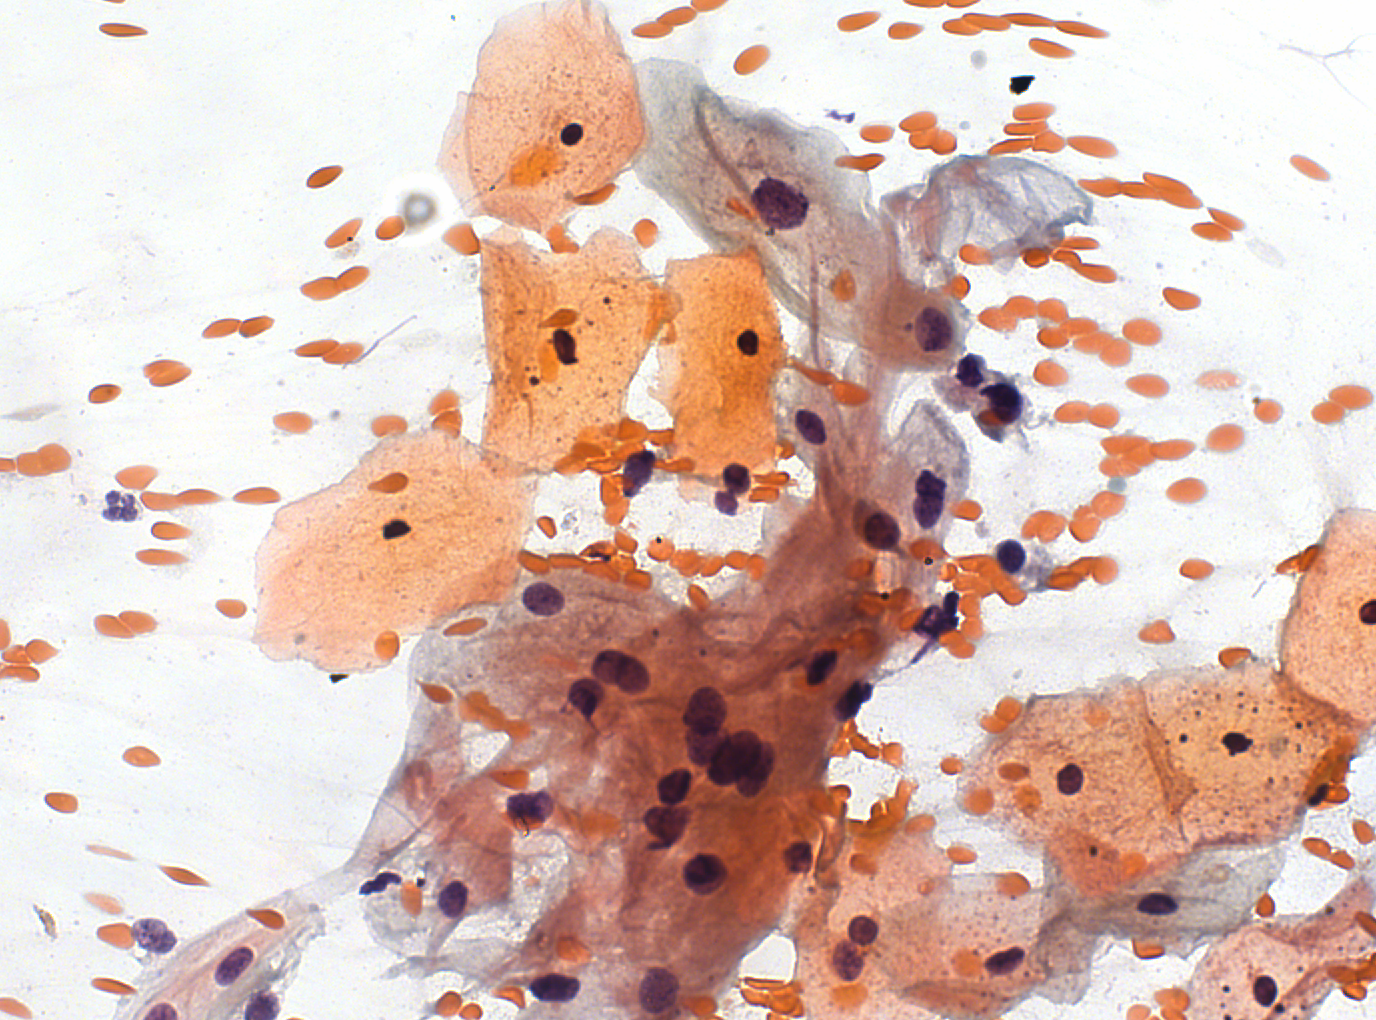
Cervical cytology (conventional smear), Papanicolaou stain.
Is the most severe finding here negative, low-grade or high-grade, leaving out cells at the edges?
Low-grade (ASC-US or LSIL).
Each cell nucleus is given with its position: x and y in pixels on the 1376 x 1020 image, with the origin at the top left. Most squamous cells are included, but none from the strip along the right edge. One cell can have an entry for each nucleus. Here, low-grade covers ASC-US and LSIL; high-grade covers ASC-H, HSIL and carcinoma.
Low-grade (ASC-US or LSIL): x=779, y=202; x=693, y=709; x=703, y=749; x=744, y=756; x=759, y=775
NILM: x=572, y=132; x=933, y=334; x=744, y=335; x=574, y=339; x=977, y=368; x=998, y=402; x=818, y=425; x=745, y=481; x=939, y=485; x=923, y=514; x=389, y=525; x=883, y=528; x=1003, y=545; x=539, y=601; x=605, y=657; x=815, y=662; x=630, y=671; x=590, y=694; x=844, y=701; x=1232, y=731; x=1067, y=777; x=677, y=785; x=547, y=807; x=512, y=811; x=659, y=814; x=673, y=831; x=799, y=855; x=718, y=877; x=459, y=900; x=1170, y=902; x=859, y=919; x=153, y=940; x=1007, y=957; x=220, y=970; x=844, y=972; x=557, y=984; x=1268, y=985; x=667, y=992; x=264, y=1006